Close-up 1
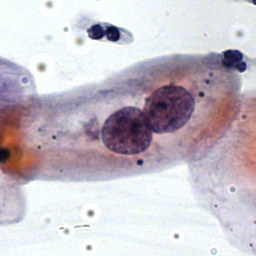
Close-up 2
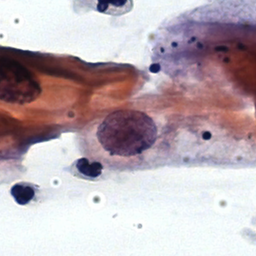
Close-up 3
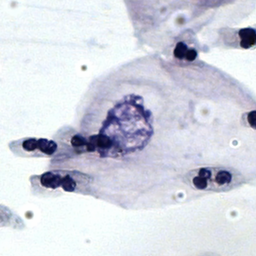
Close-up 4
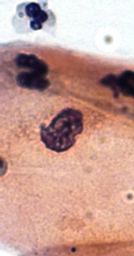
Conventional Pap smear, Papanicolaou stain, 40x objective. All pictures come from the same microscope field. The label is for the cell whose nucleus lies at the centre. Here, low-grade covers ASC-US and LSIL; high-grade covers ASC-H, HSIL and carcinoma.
Close-up 1: atypical or low-grade squamous change (ASC-US or LSIL)
Close-up 2: atypical or low-grade squamous change (ASC-US or LSIL)
Close-up 3: atypical or low-grade squamous change (ASC-US or LSIL)
Close-up 4: atypical or low-grade squamous change (ASC-US or LSIL)